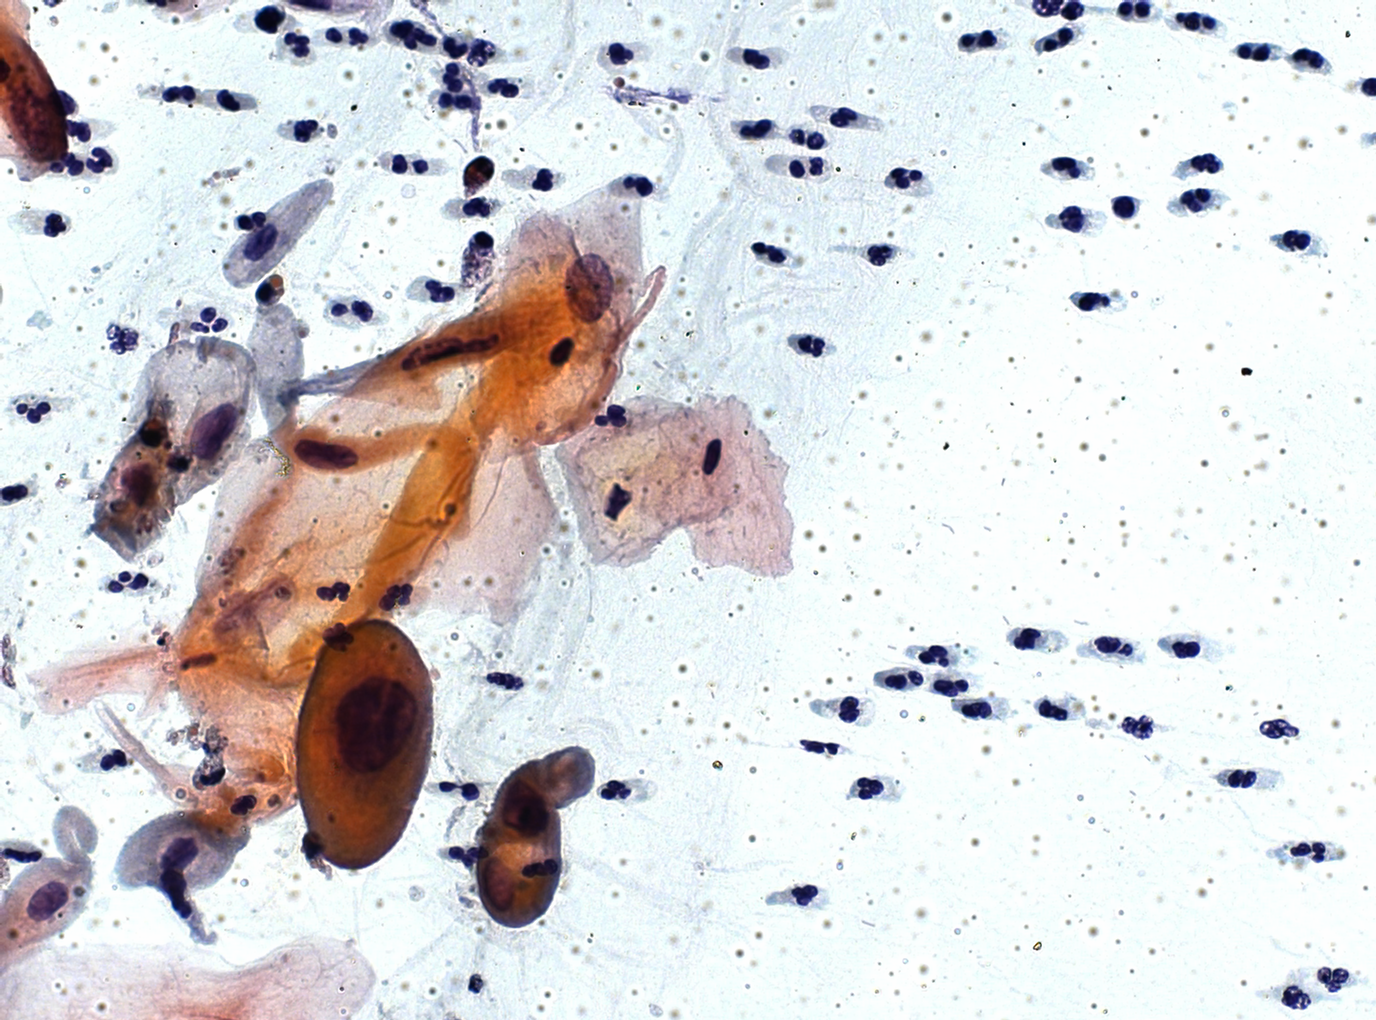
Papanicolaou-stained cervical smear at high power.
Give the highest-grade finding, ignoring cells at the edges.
Low-grade (ASC-US or LSIL).
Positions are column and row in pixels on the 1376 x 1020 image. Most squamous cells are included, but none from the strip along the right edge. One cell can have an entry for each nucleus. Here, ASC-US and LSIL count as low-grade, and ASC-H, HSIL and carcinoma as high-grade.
Low-grade (ASC-US or LSIL): column 592, row 285; column 450, row 347; column 215, row 430; column 322, row 456; column 377, row 715; column 523, row 807; column 180, row 853; column 498, row 883; column 44, row 896
NILM: column 262, row 237; column 563, row 347; column 712, row 453; column 610, row 498